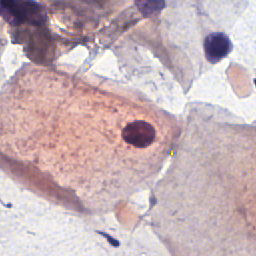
Pap test, conventional preparation, light microscopy.
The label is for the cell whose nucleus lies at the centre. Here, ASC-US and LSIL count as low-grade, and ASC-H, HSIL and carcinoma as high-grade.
Interpretation: negative (NILM).